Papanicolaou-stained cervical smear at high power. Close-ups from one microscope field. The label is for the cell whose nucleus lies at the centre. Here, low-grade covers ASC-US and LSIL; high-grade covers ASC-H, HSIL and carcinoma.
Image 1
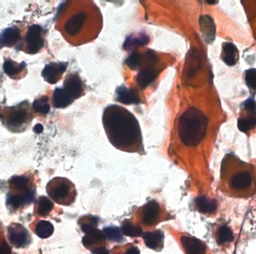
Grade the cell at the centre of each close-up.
Classified as high-grade squamous abnormality (ASC-H, HSIL or carcinoma).
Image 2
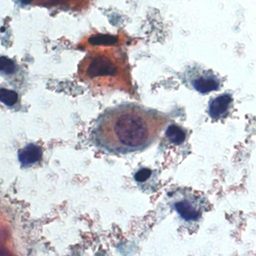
Read as negative (NILM).
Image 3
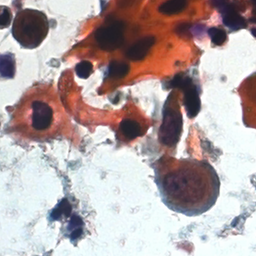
Read as high-grade squamous abnormality (ASC-H, HSIL or carcinoma).
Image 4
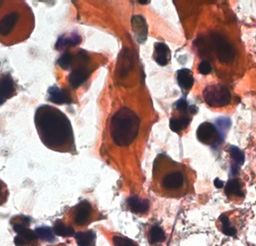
Interpretation: low-grade (ASC-US or LSIL).
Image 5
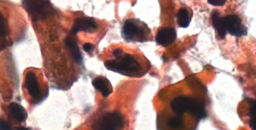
Interpretation: high-grade squamous abnormality (ASC-H, HSIL or carcinoma).